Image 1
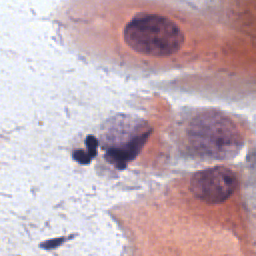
Conventional Pap smear, Papanicolaou stain, 40x objective.
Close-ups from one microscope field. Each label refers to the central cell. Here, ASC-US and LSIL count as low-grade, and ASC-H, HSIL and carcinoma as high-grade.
Read as atypical or low-grade squamous change (ASC-US or LSIL).
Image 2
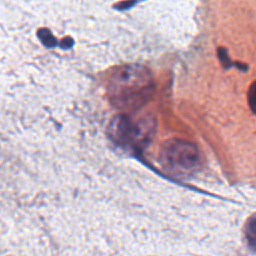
Atypical or low-grade squamous change (ASC-US or LSIL).
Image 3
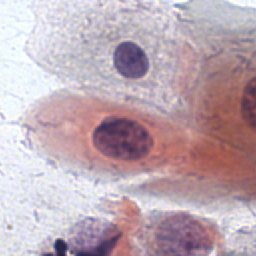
Read as atypical or low-grade squamous change (ASC-US or LSIL).
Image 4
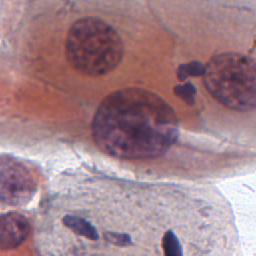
Read as atypical or low-grade squamous change (ASC-US or LSIL).